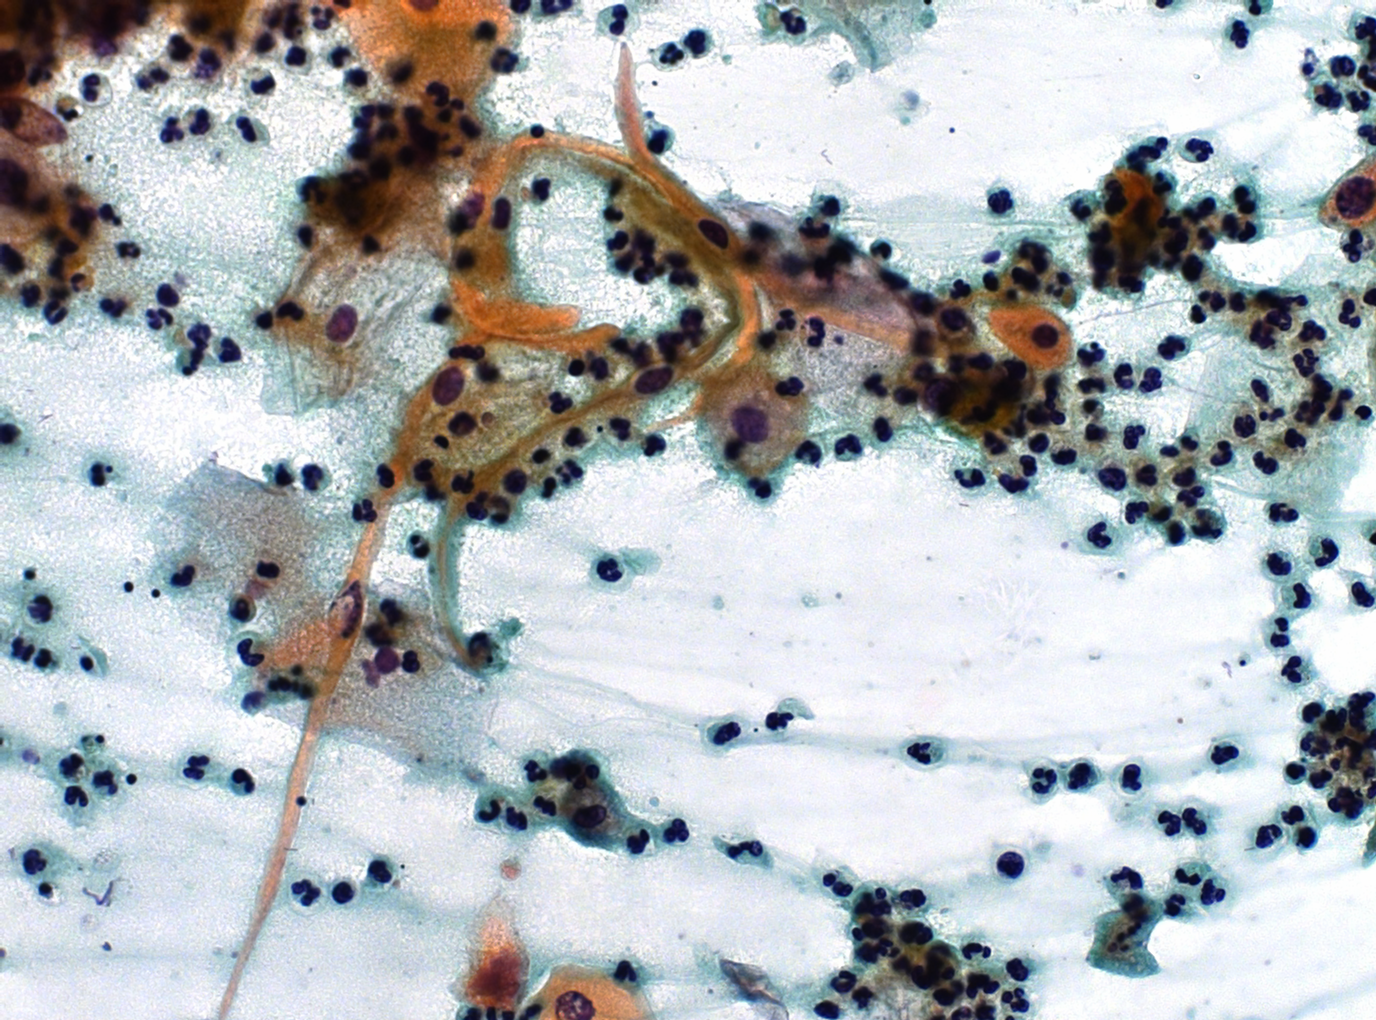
Conventional Pap smear, Papanicolaou stain, 40x objective.
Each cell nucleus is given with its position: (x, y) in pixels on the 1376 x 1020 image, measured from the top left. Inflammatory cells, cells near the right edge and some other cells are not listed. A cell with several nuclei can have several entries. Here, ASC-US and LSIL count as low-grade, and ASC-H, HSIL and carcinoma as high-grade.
High-grade at (468, 217)
High-grade at (715, 234)
Low-grade at (344, 310)
Low-grade at (1044, 337)
High-grade at (654, 378)
Low-grade at (450, 387)
Low-grade at (751, 419)
NILM at (264, 566)
High-grade at (348, 612)
NILM at (388, 658)
Low-grade at (578, 1012)
Listed nuclei by grade: 5 low-grade, 4 high-grade and 2 NILM.
Highest grade among these cells: high-grade (ASC-H or worse).